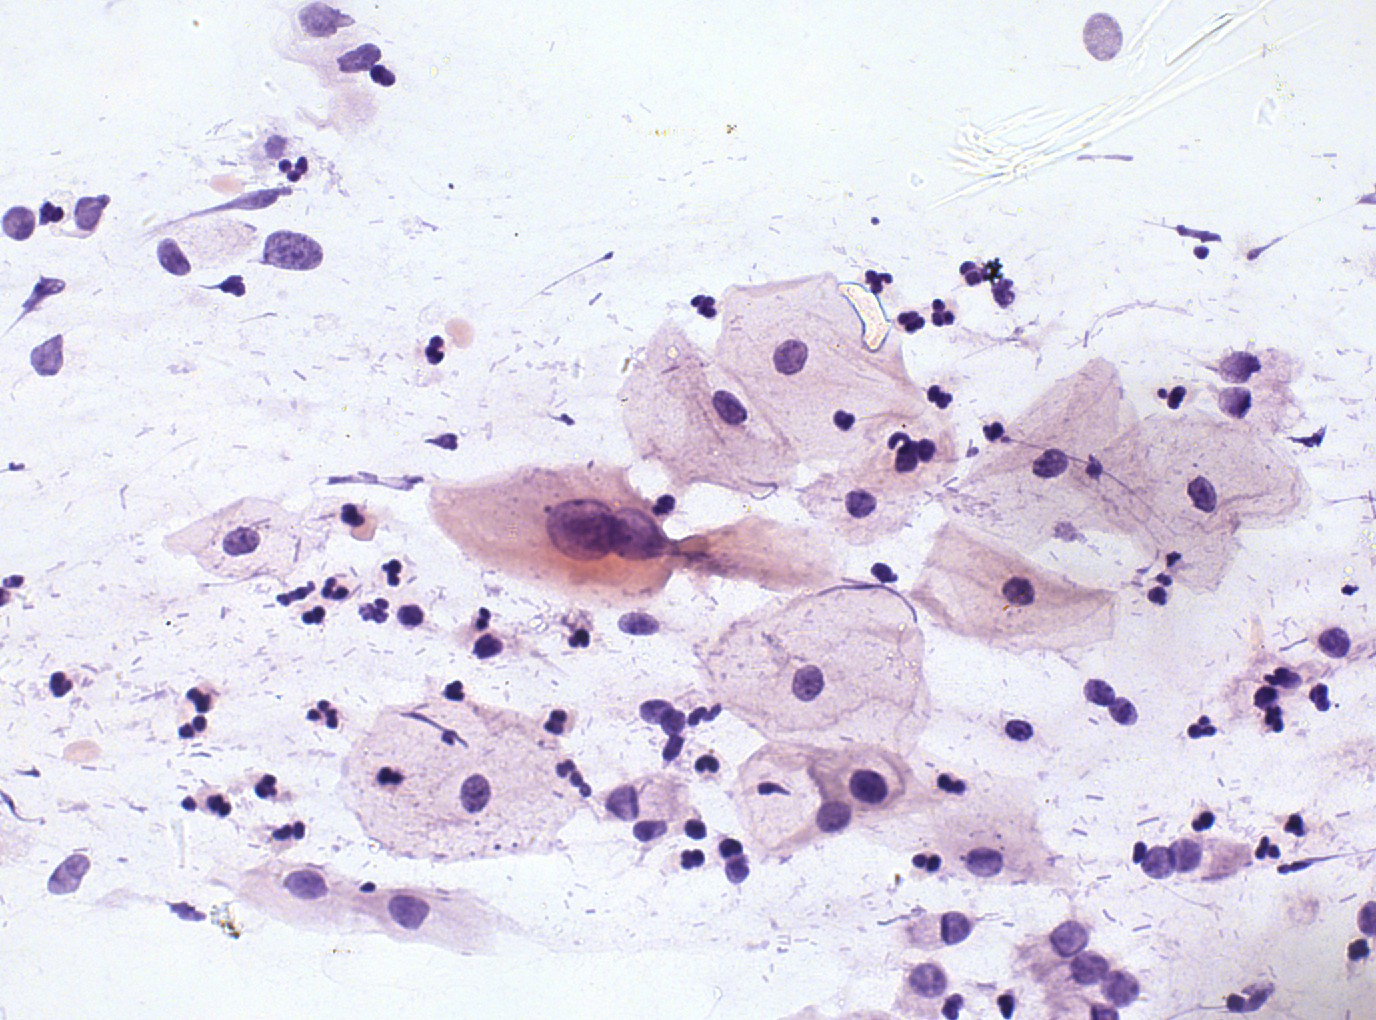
Cervical cytology (conventional smear), Papanicolaou stain.
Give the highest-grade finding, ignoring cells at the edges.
Low-grade (ASC-US or LSIL).
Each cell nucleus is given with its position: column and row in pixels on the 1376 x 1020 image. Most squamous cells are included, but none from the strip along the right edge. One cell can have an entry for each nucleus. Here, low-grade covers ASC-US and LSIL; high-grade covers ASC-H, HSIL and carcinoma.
- column 368, row 50: NILM
- column 174, row 259: NILM
- column 782, row 350: NILM
- column 735, row 404: NILM
- column 1053, row 463: NILM
- column 1211, row 493: NILM
- column 854, row 505: NILM
- column 575, row 524: low-grade
- column 630, row 530: low-grade
- column 242, row 540: NILM
- column 1016, row 584: NILM
- column 807, row 690: NILM
- column 465, row 783: NILM
- column 864, row 788: NILM
- column 624, row 803: NILM
- column 831, row 815: NILM
- column 1182, row 854: NILM
- column 1163, row 860: NILM
- column 984, row 866: NILM
- column 302, row 884: NILM
- column 411, row 920: NILM
- column 953, row 933: NILM
- column 1068, row 936: NILM
- column 1088, row 971: NILM
Listed nuclei by grade: 22 NILM and 2 low-grade.